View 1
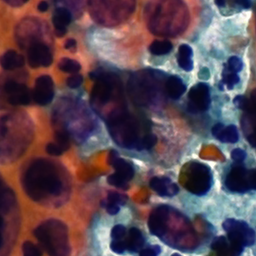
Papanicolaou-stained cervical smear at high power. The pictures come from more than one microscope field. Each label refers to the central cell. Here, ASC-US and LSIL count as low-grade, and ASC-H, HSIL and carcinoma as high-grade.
High-grade.
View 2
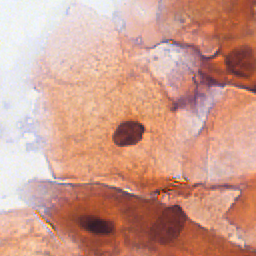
Interpretation: negative (NILM).
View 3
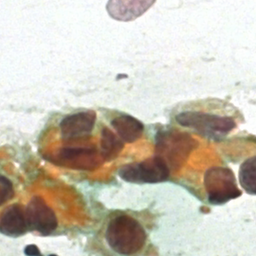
Interpretation: high-grade.
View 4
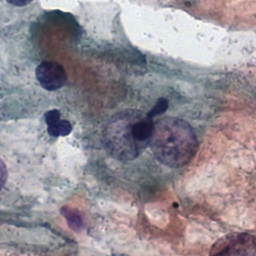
Low-grade.
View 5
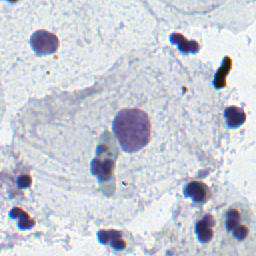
Seen here: negative (NILM).
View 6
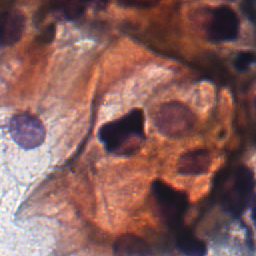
Classified as low-grade.
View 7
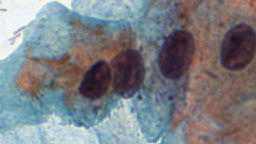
Classified as negative (NILM).
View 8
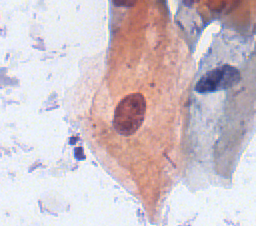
Negative (NILM).